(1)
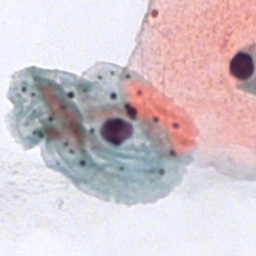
Cervical cytology (conventional smear), Papanicolaou stain.
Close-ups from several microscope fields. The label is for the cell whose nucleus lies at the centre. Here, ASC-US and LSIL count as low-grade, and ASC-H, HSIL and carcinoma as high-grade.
Interpretation: negative for intraepithelial lesion or malignancy (NILM).
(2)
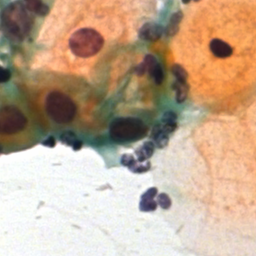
Negative for intraepithelial lesion or malignancy (NILM).
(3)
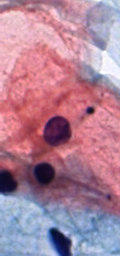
Interpretation: negative for intraepithelial lesion or malignancy (NILM).